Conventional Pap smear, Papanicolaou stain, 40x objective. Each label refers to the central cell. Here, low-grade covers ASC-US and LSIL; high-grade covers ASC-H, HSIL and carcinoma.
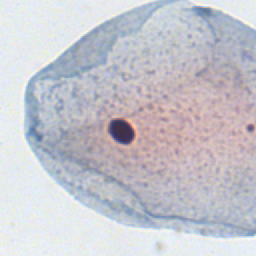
Seen here: NILM.